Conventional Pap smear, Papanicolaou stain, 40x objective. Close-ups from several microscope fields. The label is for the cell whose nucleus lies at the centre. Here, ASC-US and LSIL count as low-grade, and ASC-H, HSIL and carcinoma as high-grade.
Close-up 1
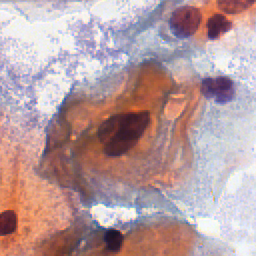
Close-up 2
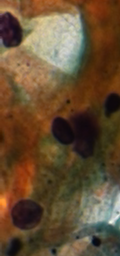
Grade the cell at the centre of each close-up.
Close-up 1: low-grade (ASC-US or LSIL)
Close-up 2: negative (NILM)